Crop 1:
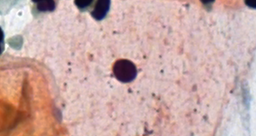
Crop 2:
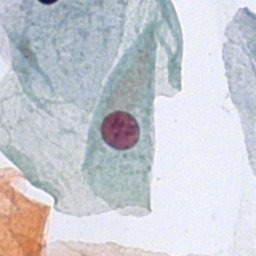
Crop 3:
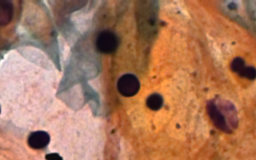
Papanicolaou-stained cervical smear at high power.
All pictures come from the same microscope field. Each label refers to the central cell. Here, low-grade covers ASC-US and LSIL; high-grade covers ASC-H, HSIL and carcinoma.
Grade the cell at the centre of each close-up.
Crop 1: negative (NILM)
Crop 2: negative (NILM)
Crop 3: negative (NILM)